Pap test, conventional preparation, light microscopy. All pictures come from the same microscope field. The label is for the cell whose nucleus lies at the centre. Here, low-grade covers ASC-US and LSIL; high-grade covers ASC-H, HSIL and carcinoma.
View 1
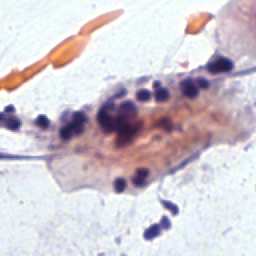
{"grade": "NILM"}
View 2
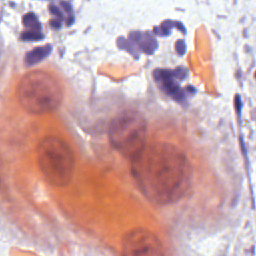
{"grade": "low-grade"}
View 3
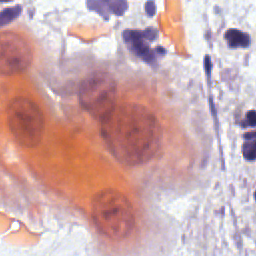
{"grade": "low-grade"}
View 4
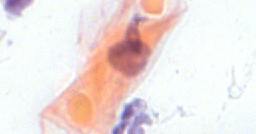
{"grade": "NILM"}
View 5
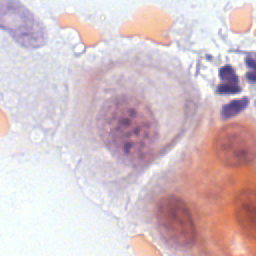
{"grade": "low-grade"}
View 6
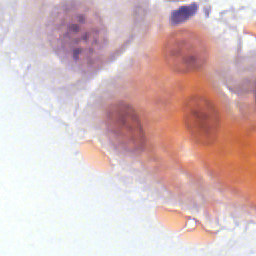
{"grade": "NILM"}
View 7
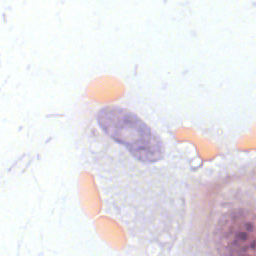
{"grade": "low-grade"}
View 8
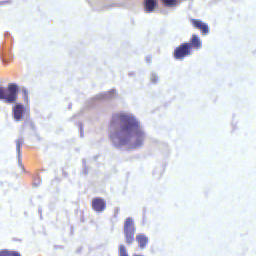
{"grade": "NILM"}